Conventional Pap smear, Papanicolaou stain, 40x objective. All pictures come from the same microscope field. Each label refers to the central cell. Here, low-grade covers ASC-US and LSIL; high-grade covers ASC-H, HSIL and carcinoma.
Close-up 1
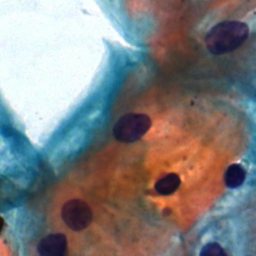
NILM.
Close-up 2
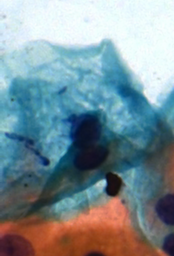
Read as NILM.
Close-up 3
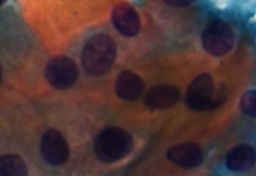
Classified as NILM.
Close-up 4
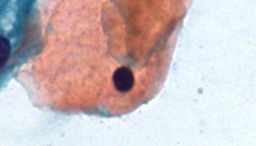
NILM.
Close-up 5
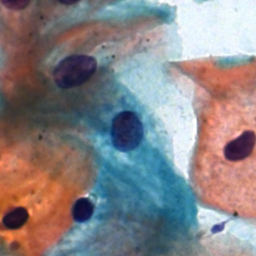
Interpretation: NILM.
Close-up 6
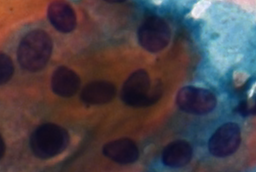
Classified as NILM.
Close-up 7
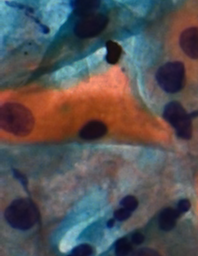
Classified as NILM.
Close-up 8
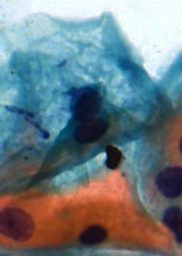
NILM.